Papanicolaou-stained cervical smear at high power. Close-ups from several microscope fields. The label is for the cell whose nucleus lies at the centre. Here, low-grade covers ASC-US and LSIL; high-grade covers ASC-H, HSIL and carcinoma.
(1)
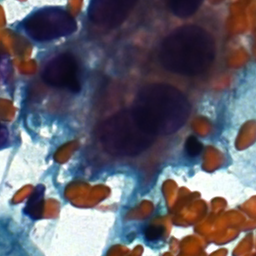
Grade: high-grade
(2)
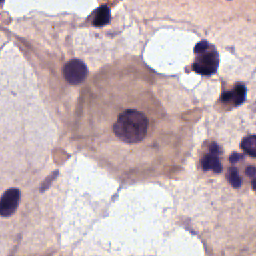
Grade: negative (NILM)
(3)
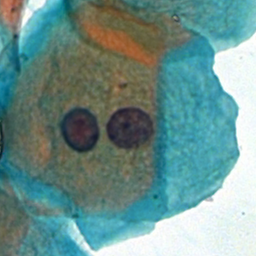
Grade: atypical or low-grade squamous change (ASC-US or LSIL)
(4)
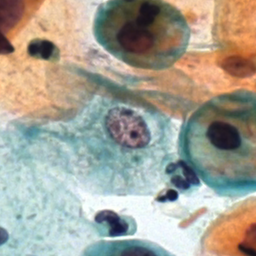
Grade: negative (NILM)
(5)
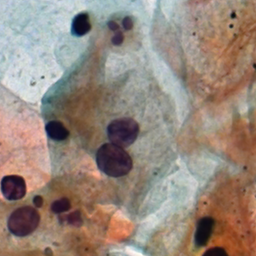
Grade: negative (NILM)